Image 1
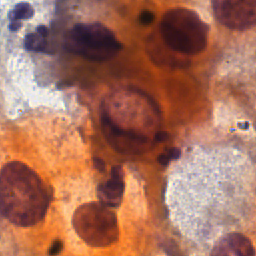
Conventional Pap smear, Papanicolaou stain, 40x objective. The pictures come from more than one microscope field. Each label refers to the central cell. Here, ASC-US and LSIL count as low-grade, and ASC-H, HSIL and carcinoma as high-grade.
Grade: low-grade range, ASC-US to LSIL
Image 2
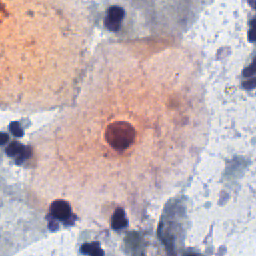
Grade: negative (NILM)
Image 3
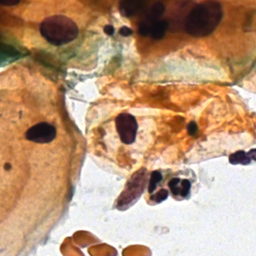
Grade: negative (NILM)
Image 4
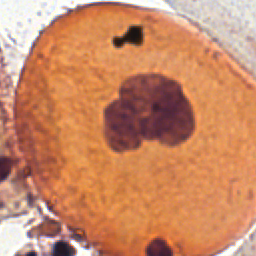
Grade: low-grade range, ASC-US to LSIL